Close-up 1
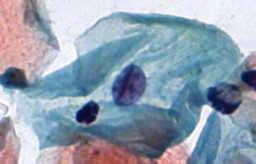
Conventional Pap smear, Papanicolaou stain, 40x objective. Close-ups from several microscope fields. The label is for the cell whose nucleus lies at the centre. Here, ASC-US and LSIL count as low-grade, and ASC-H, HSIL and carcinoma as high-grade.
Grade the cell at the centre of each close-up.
Interpretation: negative for intraepithelial lesion or malignancy (NILM).
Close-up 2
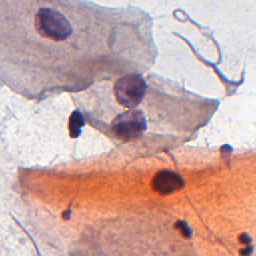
Read as negative for intraepithelial lesion or malignancy (NILM).
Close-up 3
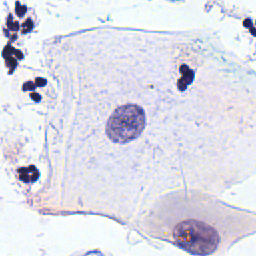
Seen here: negative for intraepithelial lesion or malignancy (NILM).
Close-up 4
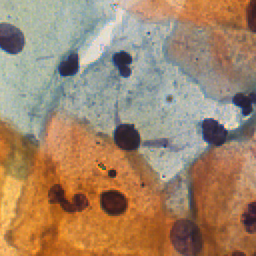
Classified as negative for intraepithelial lesion or malignancy (NILM).
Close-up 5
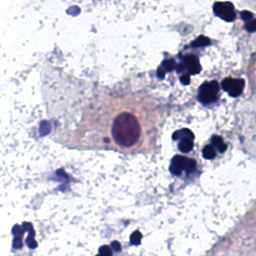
Classified as negative for intraepithelial lesion or malignancy (NILM).